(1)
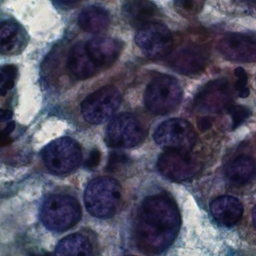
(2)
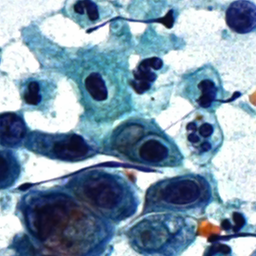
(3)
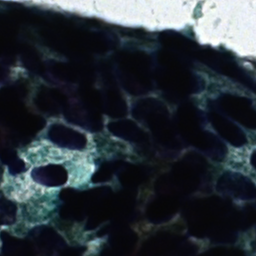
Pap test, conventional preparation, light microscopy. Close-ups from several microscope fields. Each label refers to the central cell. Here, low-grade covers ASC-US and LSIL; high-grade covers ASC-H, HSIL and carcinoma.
{"image_1": "high-grade", "image_2": "high-grade", "image_3": "high-grade"}